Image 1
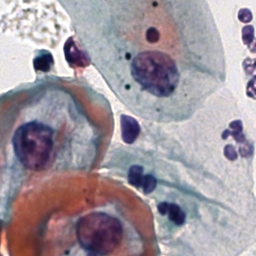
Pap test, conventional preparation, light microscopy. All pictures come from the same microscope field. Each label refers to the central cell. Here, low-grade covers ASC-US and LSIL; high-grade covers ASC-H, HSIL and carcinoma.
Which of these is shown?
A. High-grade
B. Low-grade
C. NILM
C. NILM
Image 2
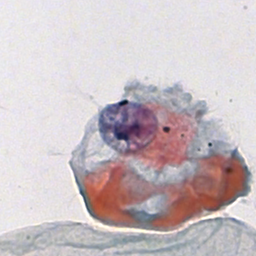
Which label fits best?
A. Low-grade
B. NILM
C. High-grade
A. Low-grade